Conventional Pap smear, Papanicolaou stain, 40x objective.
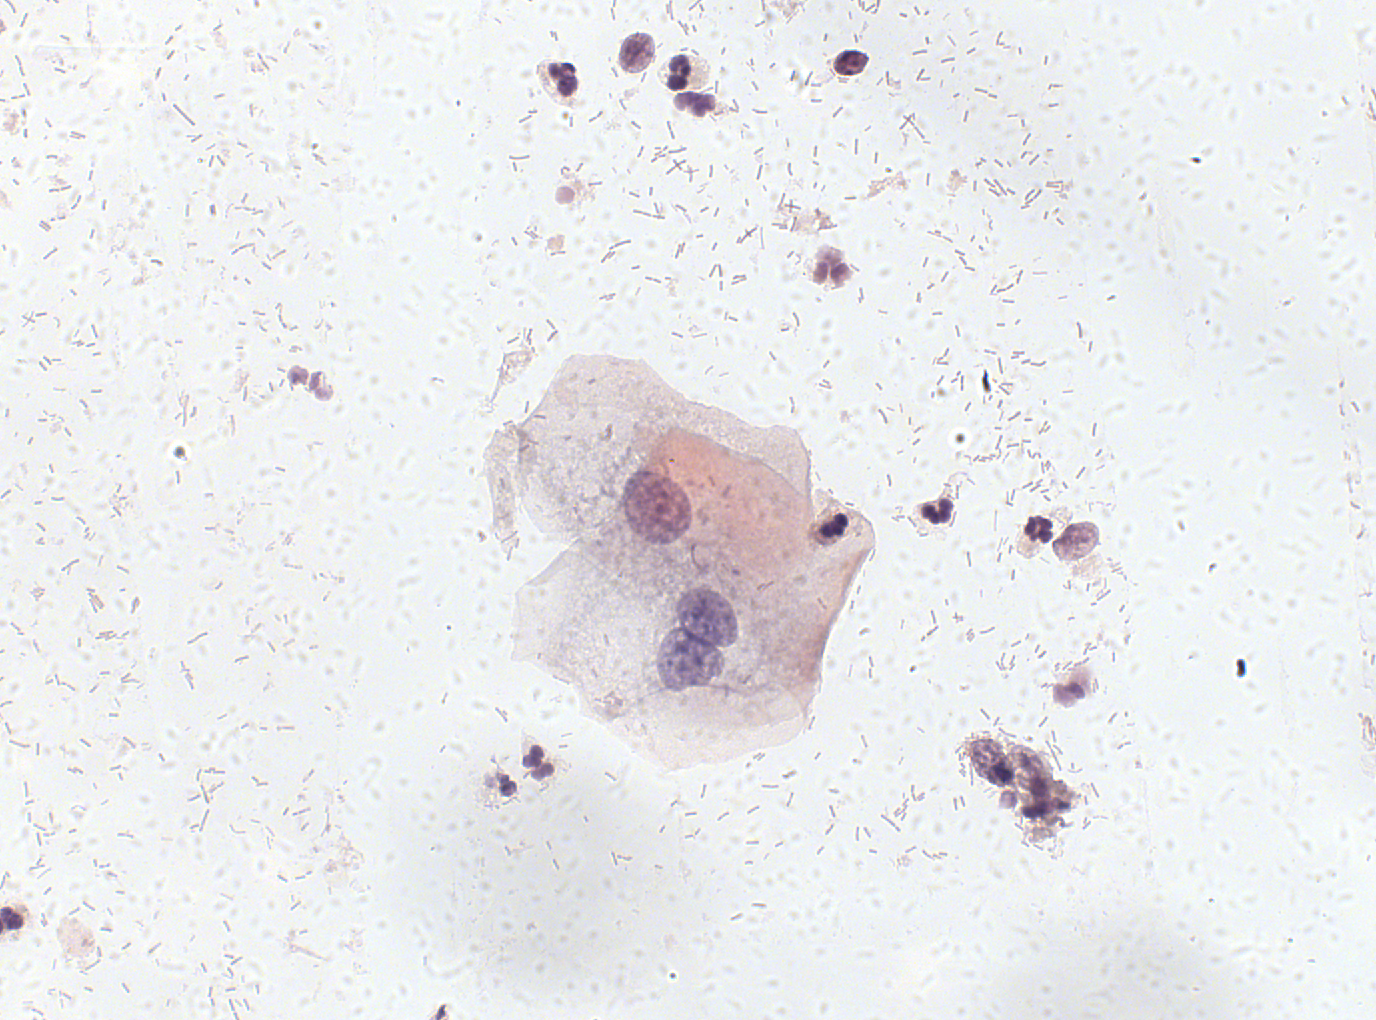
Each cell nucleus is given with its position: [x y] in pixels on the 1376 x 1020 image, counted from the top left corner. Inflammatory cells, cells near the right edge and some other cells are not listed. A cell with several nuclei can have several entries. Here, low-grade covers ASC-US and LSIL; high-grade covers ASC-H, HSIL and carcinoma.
1. Atypical or low-grade squamous change (ASC-US or LSIL): [665 507]
2. Atypical or low-grade squamous change (ASC-US or LSIL): [708 615]
3. Atypical or low-grade squamous change (ASC-US or LSIL): [690 664]
Most severe finding listed: atypical or low-grade squamous change (ASC-US or LSIL).